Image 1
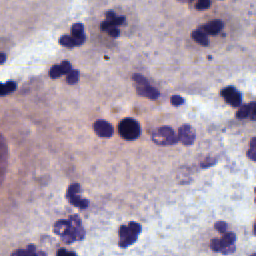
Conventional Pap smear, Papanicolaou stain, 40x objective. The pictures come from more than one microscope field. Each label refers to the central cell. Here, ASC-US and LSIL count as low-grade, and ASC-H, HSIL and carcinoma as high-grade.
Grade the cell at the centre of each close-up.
Read as NILM.
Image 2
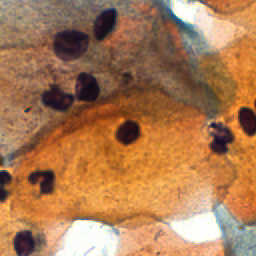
Read as NILM.
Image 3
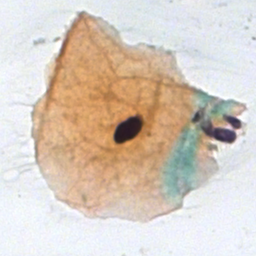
Interpretation: NILM.
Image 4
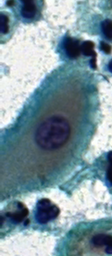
Seen here: low-grade.
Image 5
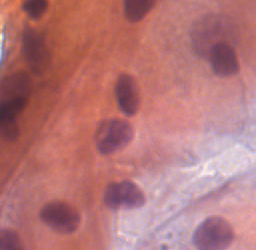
NILM.
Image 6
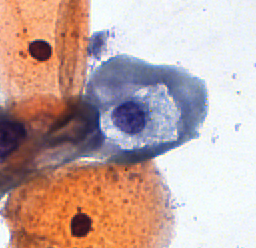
Interpretation: low-grade.